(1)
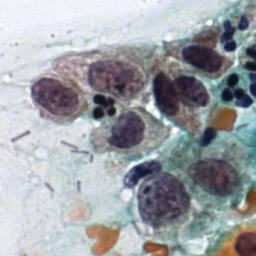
Cervical cytology (conventional smear), Papanicolaou stain.
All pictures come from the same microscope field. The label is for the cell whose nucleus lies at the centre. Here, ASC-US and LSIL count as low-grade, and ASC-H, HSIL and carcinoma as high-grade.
Grade: high-grade
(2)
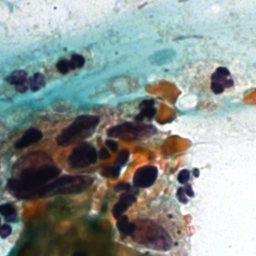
Grade: high-grade
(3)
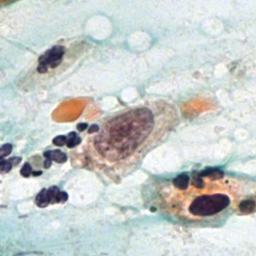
Grade: high-grade
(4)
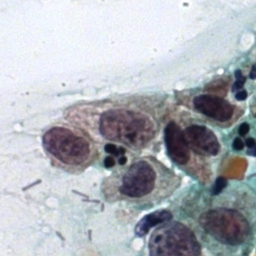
Grade: high-grade
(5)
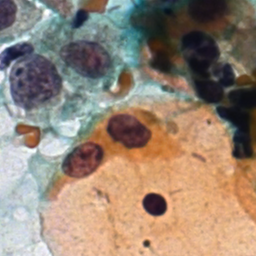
Grade: high-grade